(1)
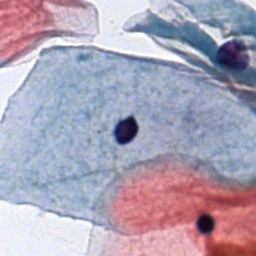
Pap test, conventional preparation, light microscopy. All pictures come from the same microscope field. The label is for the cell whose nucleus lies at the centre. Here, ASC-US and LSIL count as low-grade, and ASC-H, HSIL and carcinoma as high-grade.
Read as NILM.
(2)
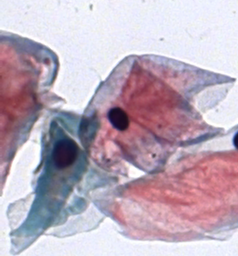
Seen here: NILM.
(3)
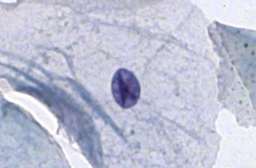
NILM.
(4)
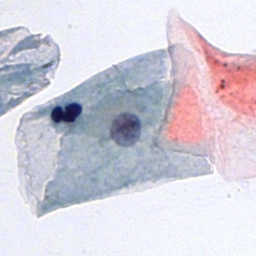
Read as NILM.
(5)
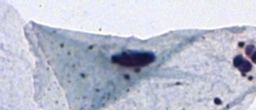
Classified as NILM.
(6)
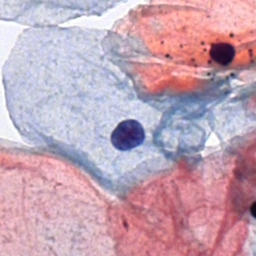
Classified as NILM.